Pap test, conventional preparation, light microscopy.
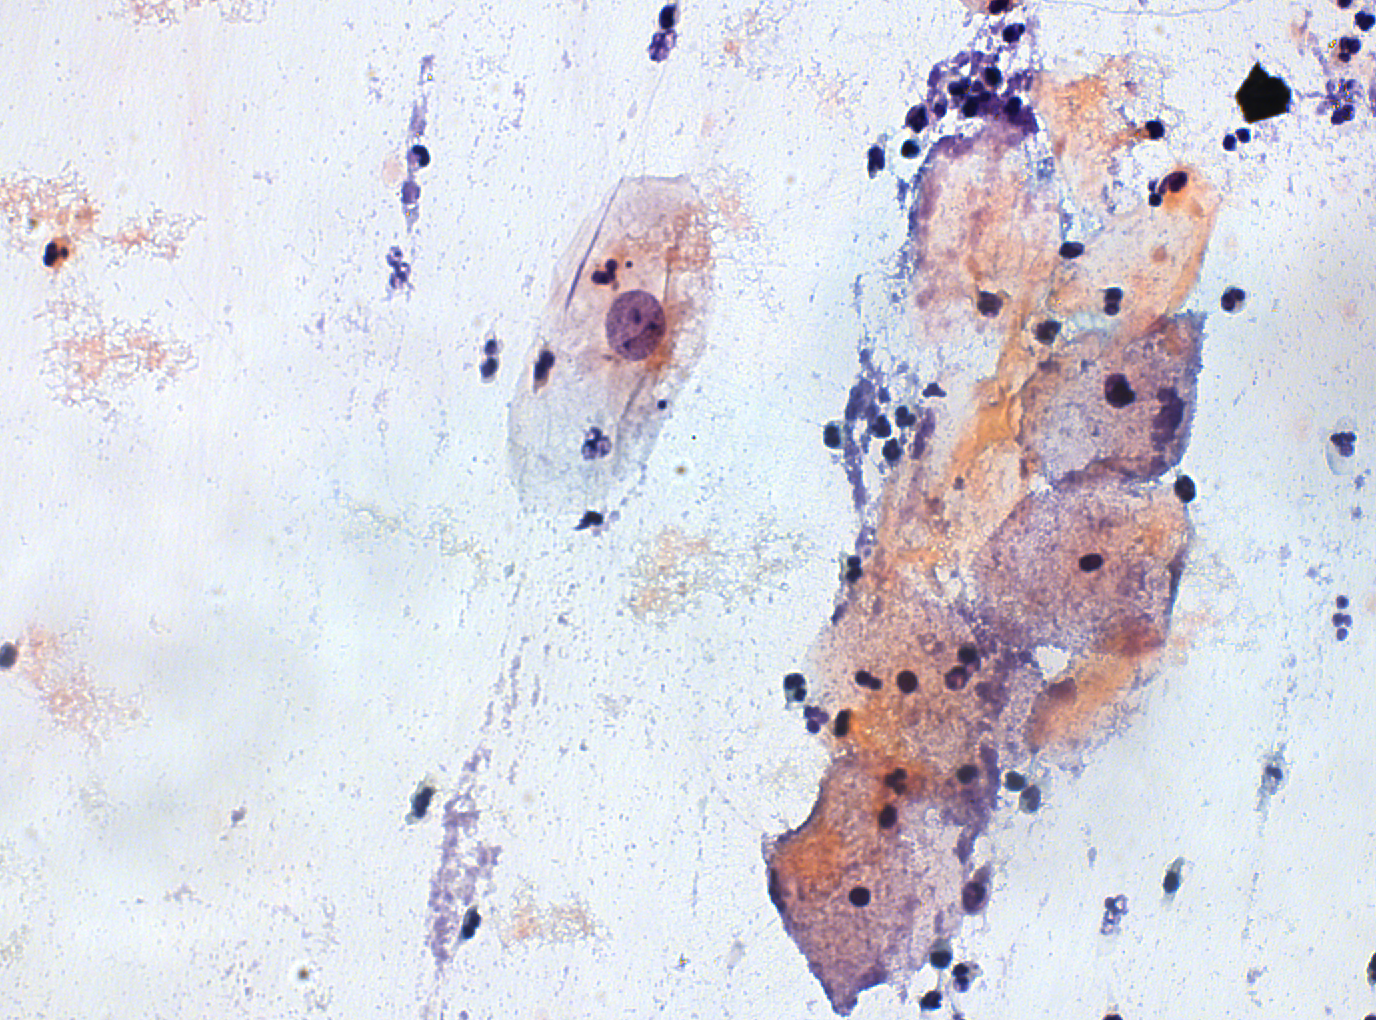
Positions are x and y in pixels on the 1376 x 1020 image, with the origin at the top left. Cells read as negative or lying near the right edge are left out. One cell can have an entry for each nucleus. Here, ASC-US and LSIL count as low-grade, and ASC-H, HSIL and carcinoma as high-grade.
Low-grade at x=635, y=327
Most severe finding listed: low-grade (ASC-US or LSIL).